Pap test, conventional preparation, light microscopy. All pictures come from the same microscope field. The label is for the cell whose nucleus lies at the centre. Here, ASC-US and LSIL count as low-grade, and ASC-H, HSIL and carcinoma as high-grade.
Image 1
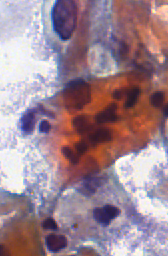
NILM.
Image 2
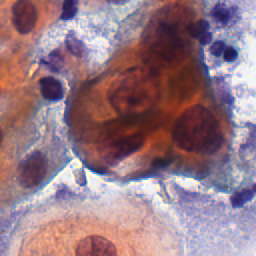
Classified as low-grade.
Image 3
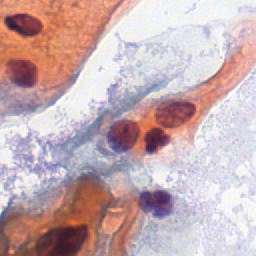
Classified as NILM.
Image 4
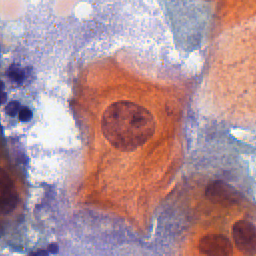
Seen here: low-grade.
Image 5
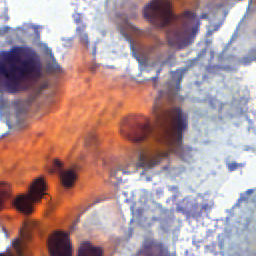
Seen here: NILM.
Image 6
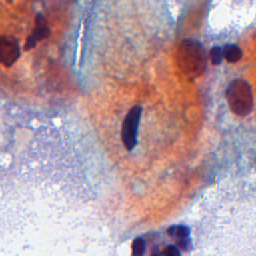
Interpretation: NILM.
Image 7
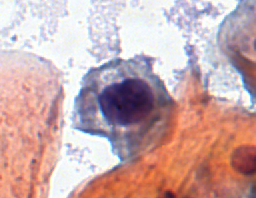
Classified as low-grade.
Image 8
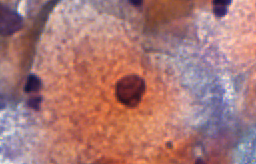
Read as NILM.